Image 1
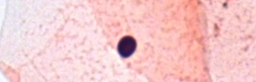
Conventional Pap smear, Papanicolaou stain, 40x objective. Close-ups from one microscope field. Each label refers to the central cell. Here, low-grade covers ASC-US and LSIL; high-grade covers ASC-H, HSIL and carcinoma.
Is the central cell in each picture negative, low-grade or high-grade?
Negative for intraepithelial lesion or malignancy (NILM).
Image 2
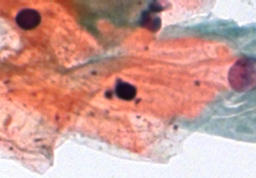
Interpretation: negative for intraepithelial lesion or malignancy (NILM).
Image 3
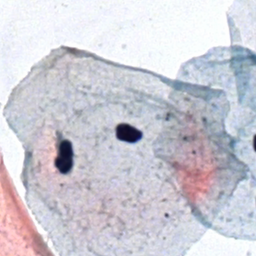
Negative for intraepithelial lesion or malignancy (NILM).
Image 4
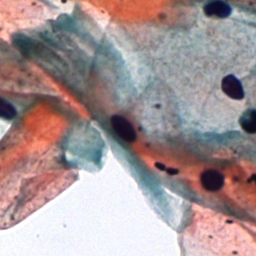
Read as negative for intraepithelial lesion or malignancy (NILM).